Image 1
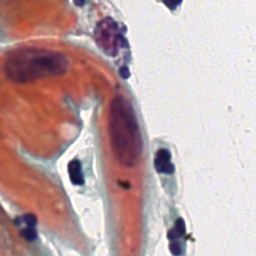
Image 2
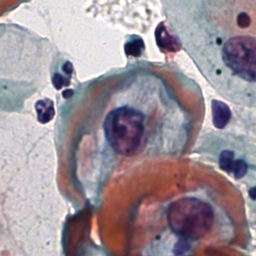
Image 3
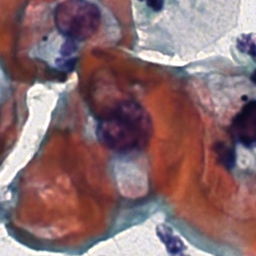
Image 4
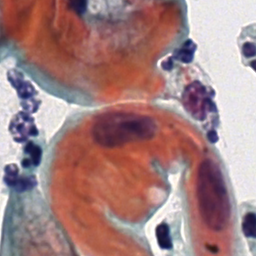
Cervical cytology (conventional smear), Papanicolaou stain.
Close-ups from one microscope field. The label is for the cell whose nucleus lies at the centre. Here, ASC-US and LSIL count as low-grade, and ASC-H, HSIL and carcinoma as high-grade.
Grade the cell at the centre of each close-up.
Image 1: atypical or low-grade squamous change (ASC-US or LSIL)
Image 2: atypical or low-grade squamous change (ASC-US or LSIL)
Image 3: atypical or low-grade squamous change (ASC-US or LSIL)
Image 4: atypical or low-grade squamous change (ASC-US or LSIL)